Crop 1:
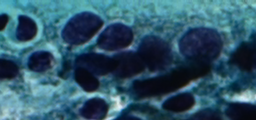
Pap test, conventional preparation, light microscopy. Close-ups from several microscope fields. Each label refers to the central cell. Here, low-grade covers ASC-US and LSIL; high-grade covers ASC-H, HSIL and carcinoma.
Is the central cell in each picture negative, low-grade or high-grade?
Seen here: high-grade squamous abnormality (ASC-H, HSIL or carcinoma).
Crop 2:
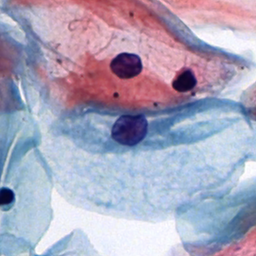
Read as NILM.
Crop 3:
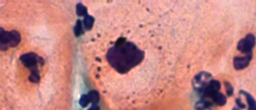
Classified as NILM.